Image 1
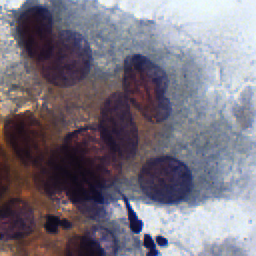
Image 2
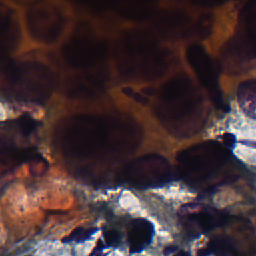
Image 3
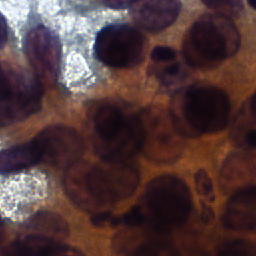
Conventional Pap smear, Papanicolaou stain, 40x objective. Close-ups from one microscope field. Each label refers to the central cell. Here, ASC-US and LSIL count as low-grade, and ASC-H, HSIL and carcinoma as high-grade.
Image 1: high-grade (ASC-H or worse)
Image 2: high-grade (ASC-H or worse)
Image 3: high-grade (ASC-H or worse)